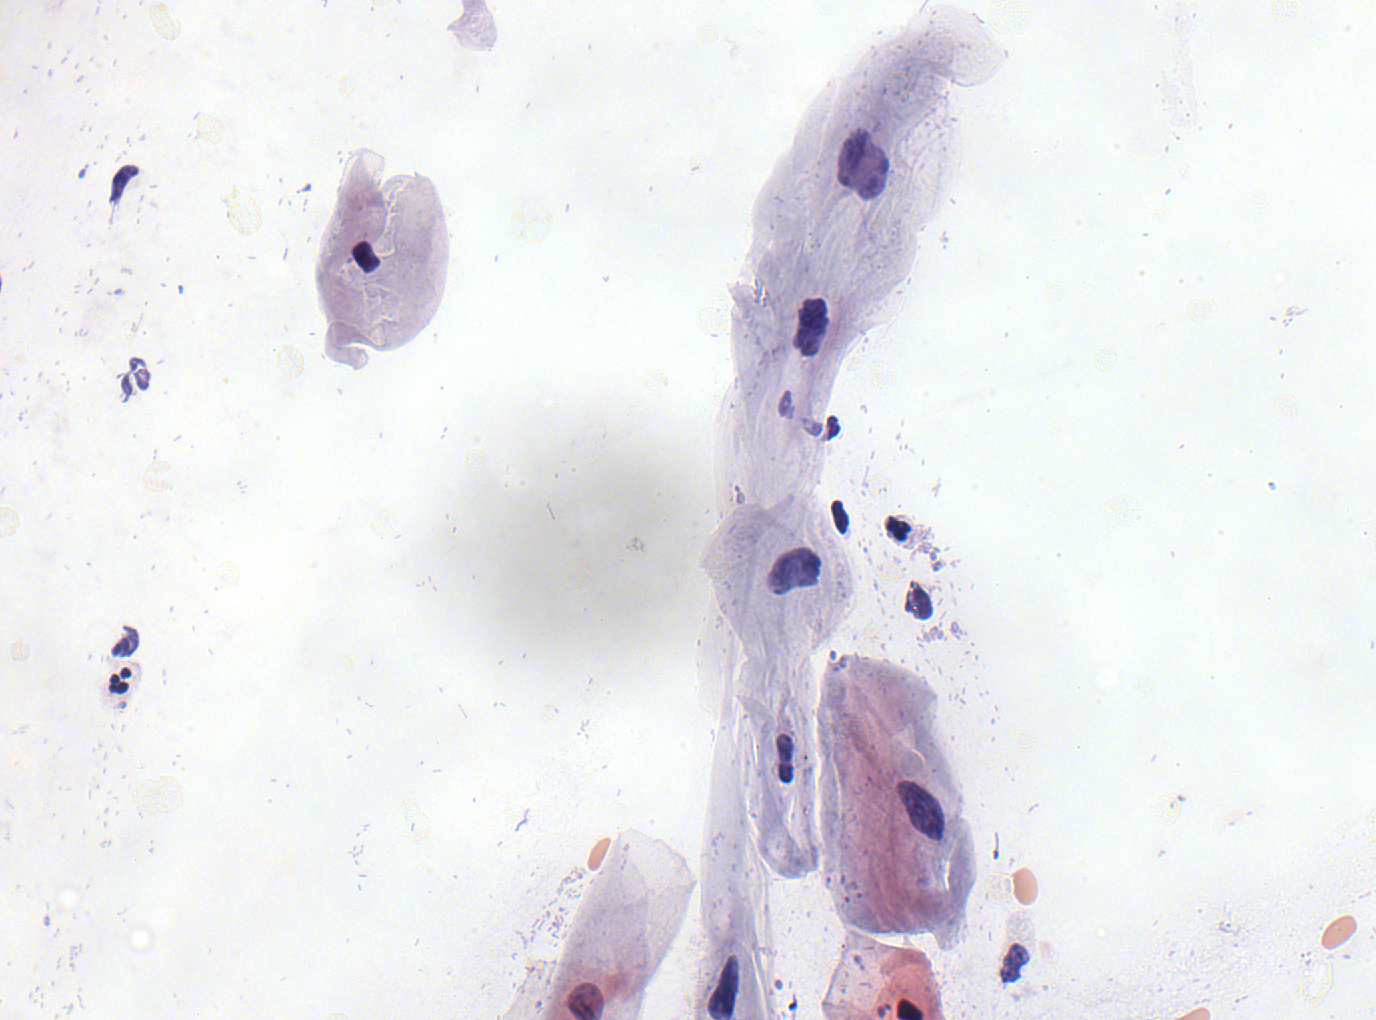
Pap test, conventional preparation, light microscopy.
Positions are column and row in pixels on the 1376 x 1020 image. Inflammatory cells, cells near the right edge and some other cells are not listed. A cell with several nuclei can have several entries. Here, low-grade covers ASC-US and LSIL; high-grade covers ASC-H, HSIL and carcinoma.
Low-grade: column 858, row 163; column 872, row 174; column 812, row 318; column 783, row 560; column 927, row 806; column 733, row 984
Negative (NILM): column 368, row 245; column 782, row 759; column 594, row 999; column 912, row 1011
Most severe finding listed: low-grade (ASC-US or LSIL).